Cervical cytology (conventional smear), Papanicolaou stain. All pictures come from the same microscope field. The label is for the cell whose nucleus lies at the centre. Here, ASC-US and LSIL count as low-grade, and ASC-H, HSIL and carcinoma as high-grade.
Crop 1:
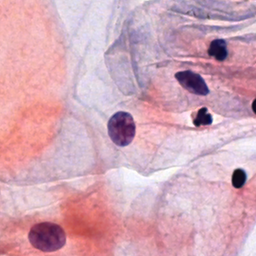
Grade: NILM
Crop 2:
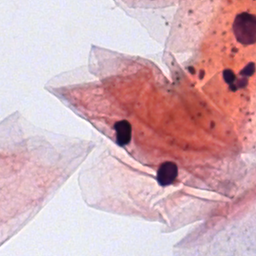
Grade: NILM
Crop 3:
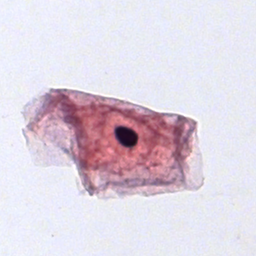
Grade: NILM
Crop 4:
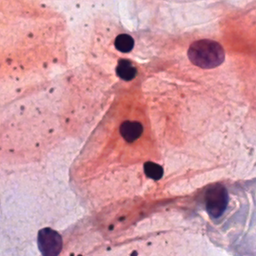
Grade: NILM